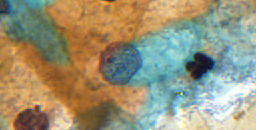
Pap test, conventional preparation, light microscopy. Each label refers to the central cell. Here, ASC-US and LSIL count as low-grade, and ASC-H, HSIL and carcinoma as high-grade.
Grade: negative (NILM)